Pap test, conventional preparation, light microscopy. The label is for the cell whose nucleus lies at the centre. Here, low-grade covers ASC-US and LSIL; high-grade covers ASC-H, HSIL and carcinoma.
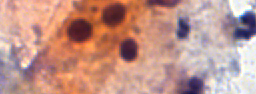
Seen here: negative (NILM).